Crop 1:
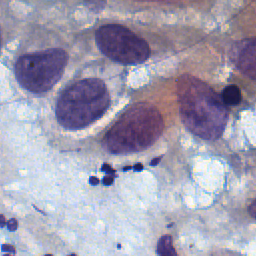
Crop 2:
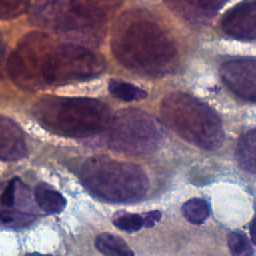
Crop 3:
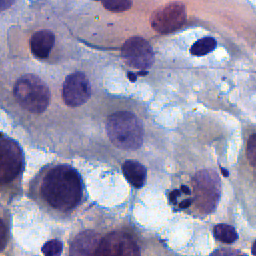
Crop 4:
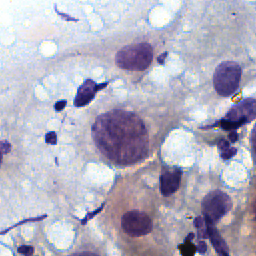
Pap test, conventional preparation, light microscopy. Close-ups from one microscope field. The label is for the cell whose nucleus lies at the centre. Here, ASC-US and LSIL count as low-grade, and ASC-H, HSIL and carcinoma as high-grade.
Crop 1: high-grade (ASC-H or worse)
Crop 2: high-grade (ASC-H or worse)
Crop 3: negative for intraepithelial lesion or malignancy (NILM)
Crop 4: high-grade (ASC-H or worse)